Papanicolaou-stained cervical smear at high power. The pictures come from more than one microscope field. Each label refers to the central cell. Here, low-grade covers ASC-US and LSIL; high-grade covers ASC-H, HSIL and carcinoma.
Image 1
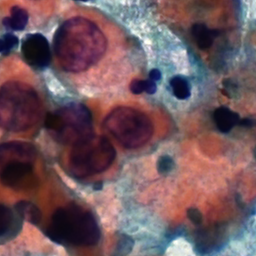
{"grade": "high-grade"}
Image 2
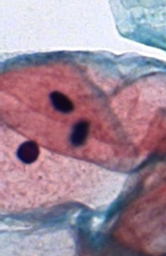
{"grade": "NILM"}
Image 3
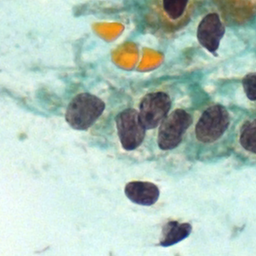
{"grade": "NILM"}
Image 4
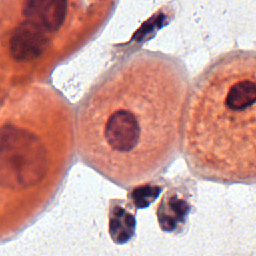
{"grade": "low-grade"}
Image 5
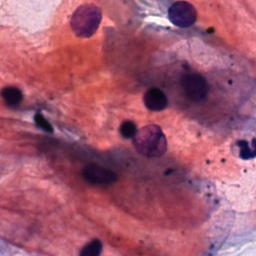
{"grade": "NILM"}
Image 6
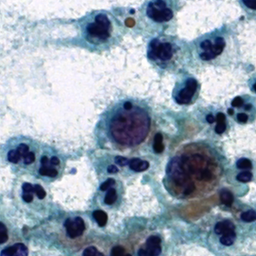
{"grade": "high-grade"}
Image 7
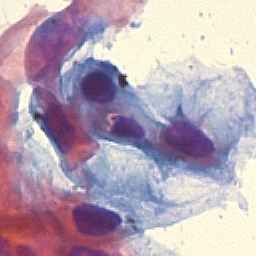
{"grade": "low-grade"}
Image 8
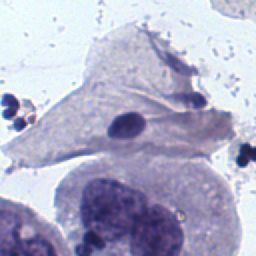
{"grade": "NILM"}